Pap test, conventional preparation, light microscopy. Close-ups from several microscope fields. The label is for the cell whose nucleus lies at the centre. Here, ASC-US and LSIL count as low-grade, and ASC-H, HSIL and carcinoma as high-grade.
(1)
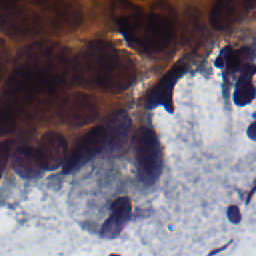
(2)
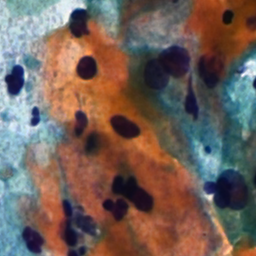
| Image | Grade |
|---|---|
| 1 | high-grade |
| 2 | negative (NILM) |